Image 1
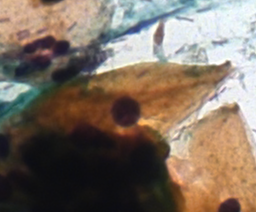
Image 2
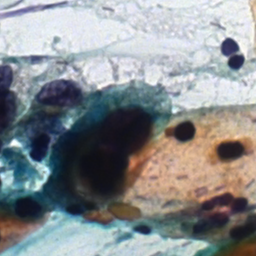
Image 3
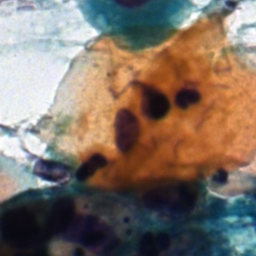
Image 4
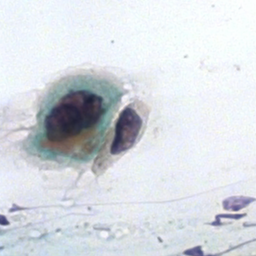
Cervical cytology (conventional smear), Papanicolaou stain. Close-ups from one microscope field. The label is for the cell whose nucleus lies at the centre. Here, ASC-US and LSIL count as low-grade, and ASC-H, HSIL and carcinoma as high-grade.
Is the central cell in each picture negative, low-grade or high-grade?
Image 1: NILM
Image 2: high-grade squamous abnormality (ASC-H, HSIL or carcinoma)
Image 3: NILM
Image 4: high-grade squamous abnormality (ASC-H, HSIL or carcinoma)